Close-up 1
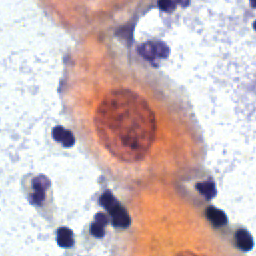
Papanicolaou-stained cervical smear at high power.
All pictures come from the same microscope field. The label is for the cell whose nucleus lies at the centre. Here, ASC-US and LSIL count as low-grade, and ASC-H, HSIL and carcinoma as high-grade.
Interpretation: atypical or low-grade squamous change (ASC-US or LSIL).
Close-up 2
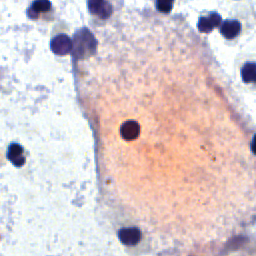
Interpretation: NILM.
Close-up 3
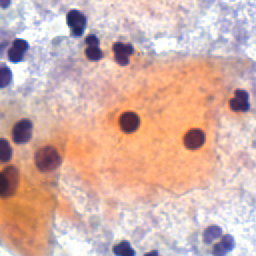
Interpretation: NILM.
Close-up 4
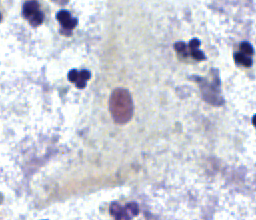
NILM.
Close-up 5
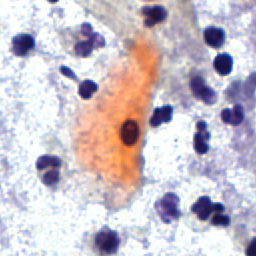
Interpretation: NILM.